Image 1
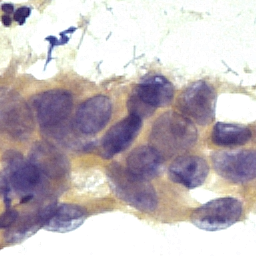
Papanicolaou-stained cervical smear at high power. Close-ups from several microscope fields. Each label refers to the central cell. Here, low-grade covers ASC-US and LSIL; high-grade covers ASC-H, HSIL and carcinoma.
{"grade": "NILM"}
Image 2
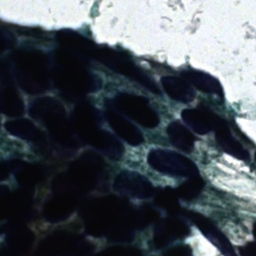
{"grade": "high-grade"}
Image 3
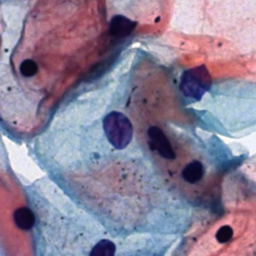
{"grade": "NILM"}